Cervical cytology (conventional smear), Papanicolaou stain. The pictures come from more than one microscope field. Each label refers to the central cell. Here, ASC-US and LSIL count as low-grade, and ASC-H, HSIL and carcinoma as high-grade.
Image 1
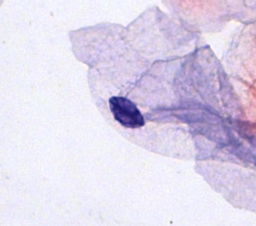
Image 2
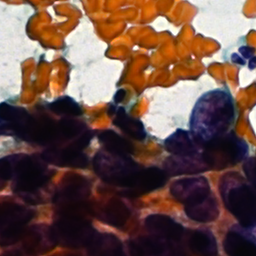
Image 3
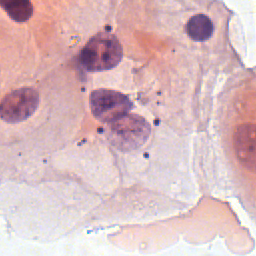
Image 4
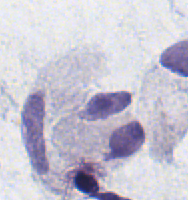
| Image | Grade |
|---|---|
| 1 | negative for intraepithelial lesion or malignancy (NILM) |
| 2 | high-grade range, ASC-H to squamous cell carcinoma |
| 3 | low-grade (ASC-US or LSIL) |
| 4 | negative for intraepithelial lesion or malignancy (NILM) |